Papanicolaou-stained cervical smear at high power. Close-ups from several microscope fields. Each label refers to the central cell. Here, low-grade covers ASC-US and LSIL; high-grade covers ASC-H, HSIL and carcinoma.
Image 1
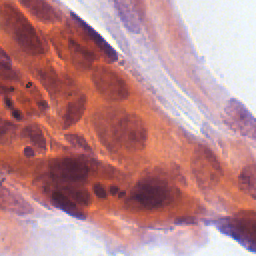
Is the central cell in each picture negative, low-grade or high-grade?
Classified as low-grade (ASC-US or LSIL).
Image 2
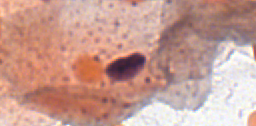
Read as negative (NILM).
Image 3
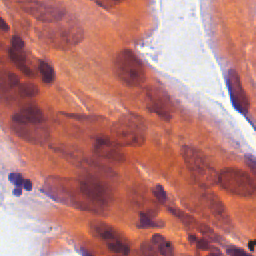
Read as low-grade (ASC-US or LSIL).
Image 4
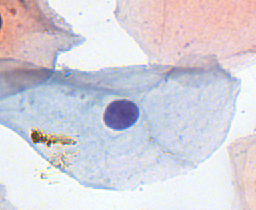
Negative (NILM).
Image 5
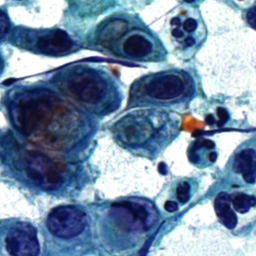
Interpretation: high-grade range, ASC-H to squamous cell carcinoma.